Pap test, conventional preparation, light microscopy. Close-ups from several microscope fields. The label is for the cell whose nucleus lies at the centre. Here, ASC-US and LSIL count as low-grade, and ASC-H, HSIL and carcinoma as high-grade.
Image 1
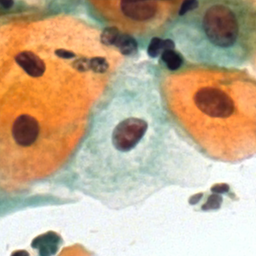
Interpretation: NILM.
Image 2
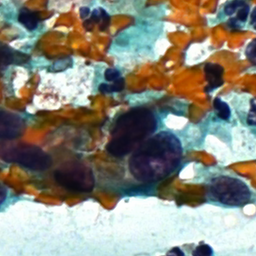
Read as high-grade (ASC-H or worse).
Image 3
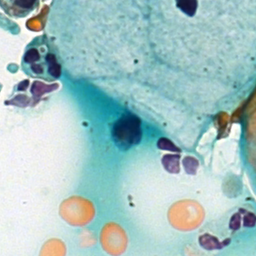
Classified as NILM.
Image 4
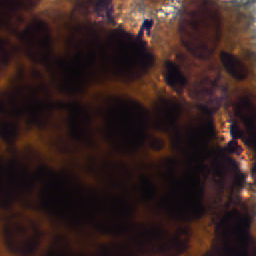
High-grade (ASC-H or worse).
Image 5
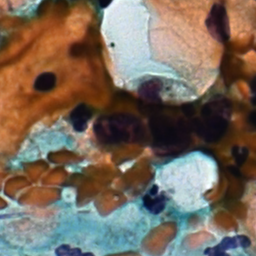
Seen here: high-grade (ASC-H or worse).